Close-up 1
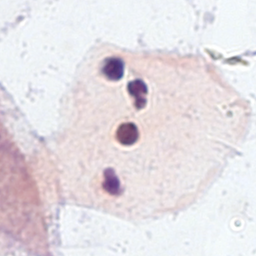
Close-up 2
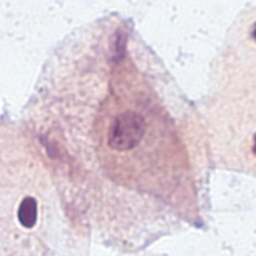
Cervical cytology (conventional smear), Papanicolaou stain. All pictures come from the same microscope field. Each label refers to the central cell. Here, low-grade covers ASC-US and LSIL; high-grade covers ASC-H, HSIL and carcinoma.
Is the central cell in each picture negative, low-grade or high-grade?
Close-up 1: NILM
Close-up 2: NILM